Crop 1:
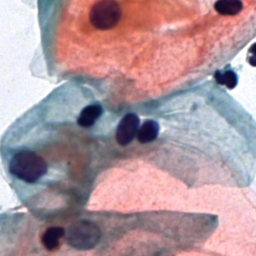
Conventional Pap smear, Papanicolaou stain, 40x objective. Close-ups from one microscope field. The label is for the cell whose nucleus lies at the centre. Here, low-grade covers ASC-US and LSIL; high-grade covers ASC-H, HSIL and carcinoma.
Classified as NILM.
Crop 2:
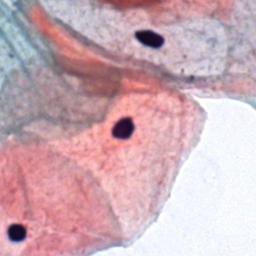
Classified as NILM.
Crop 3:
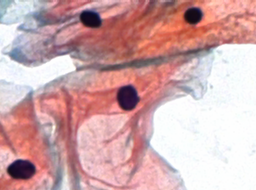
Read as NILM.
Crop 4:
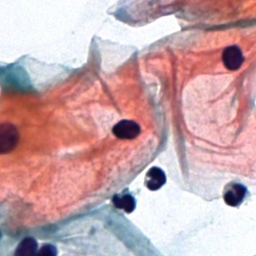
Classified as NILM.
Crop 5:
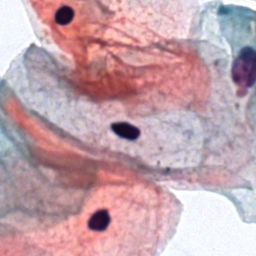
Classified as NILM.